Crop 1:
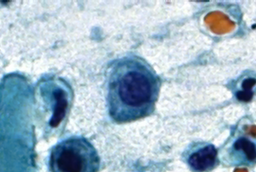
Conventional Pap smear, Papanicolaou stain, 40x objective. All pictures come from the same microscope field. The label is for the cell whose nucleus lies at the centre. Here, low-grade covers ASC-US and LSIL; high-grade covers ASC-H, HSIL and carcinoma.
Grade: high-grade squamous abnormality (ASC-H, HSIL or carcinoma)
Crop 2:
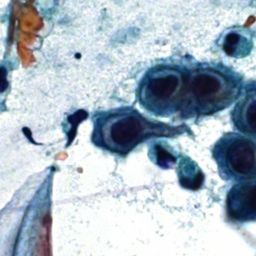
Grade: high-grade squamous abnormality (ASC-H, HSIL or carcinoma)
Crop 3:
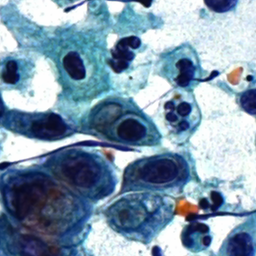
Grade: high-grade squamous abnormality (ASC-H, HSIL or carcinoma)
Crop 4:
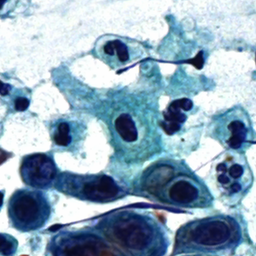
Grade: atypical or low-grade squamous change (ASC-US or LSIL)